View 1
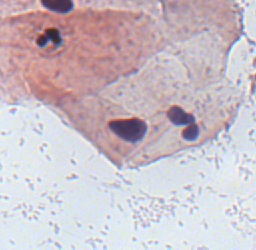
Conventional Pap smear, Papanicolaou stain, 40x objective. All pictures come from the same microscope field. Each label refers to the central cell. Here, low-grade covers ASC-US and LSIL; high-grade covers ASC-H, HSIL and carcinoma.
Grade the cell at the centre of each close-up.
Classified as negative (NILM).
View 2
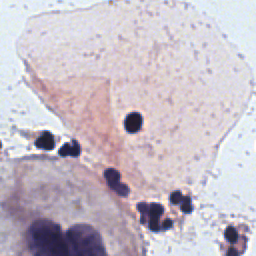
Negative (NILM).
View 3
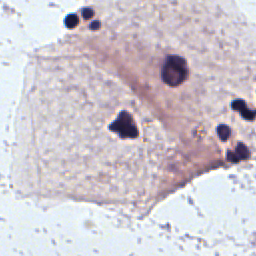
Seen here: negative (NILM).
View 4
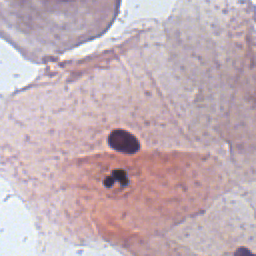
Classified as negative (NILM).
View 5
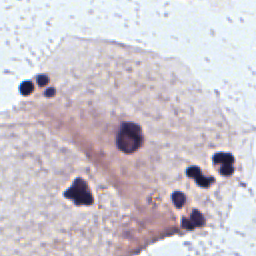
Interpretation: negative (NILM).